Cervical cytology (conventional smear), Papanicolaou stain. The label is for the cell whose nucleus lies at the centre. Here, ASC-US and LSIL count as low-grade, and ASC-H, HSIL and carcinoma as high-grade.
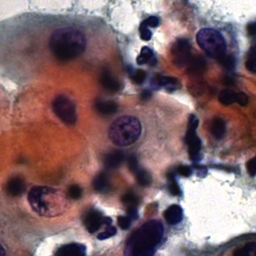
Read as low-grade range, ASC-US to LSIL.